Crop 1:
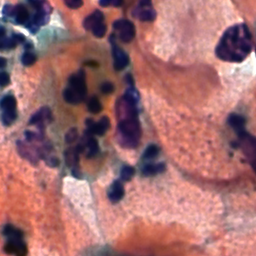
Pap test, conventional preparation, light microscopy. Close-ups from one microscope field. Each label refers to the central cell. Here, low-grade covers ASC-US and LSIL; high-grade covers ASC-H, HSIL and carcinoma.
{"grade": "NILM"}
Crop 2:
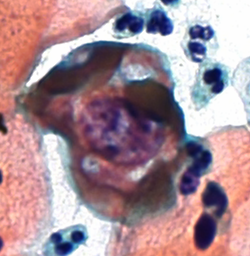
{"grade": "low-grade"}
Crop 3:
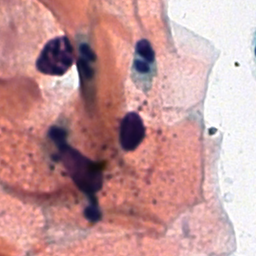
{"grade": "NILM"}
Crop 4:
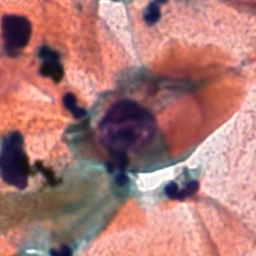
{"grade": "low-grade"}
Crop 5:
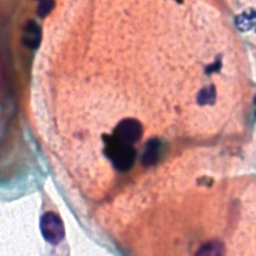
{"grade": "NILM"}
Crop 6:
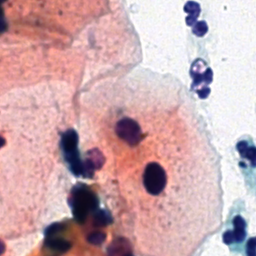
{"grade": "NILM"}